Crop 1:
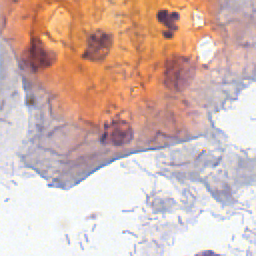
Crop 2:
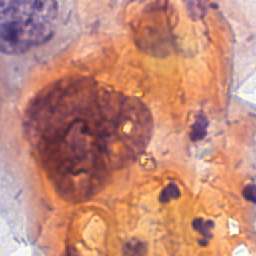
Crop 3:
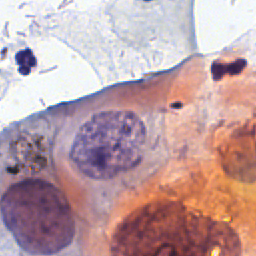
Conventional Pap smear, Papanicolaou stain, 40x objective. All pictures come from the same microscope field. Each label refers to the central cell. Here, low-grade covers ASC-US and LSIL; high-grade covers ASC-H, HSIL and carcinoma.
{"crop_1": "NILM", "crop_2": "low-grade", "crop_3": "low-grade"}